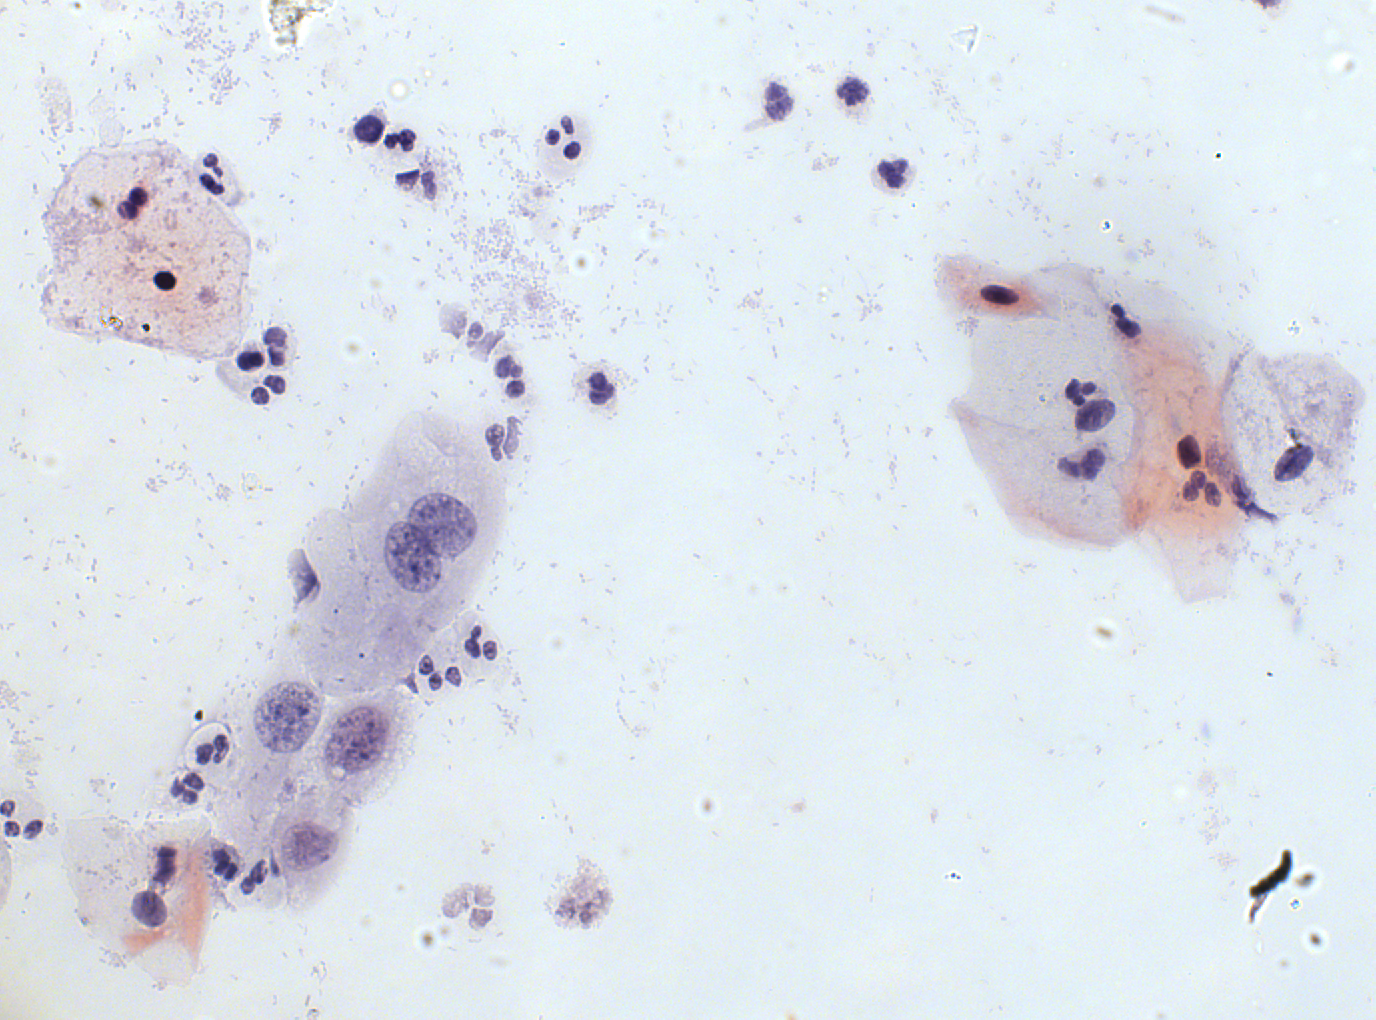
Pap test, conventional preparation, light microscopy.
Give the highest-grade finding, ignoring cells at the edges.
Low-grade (ASC-US or LSIL).
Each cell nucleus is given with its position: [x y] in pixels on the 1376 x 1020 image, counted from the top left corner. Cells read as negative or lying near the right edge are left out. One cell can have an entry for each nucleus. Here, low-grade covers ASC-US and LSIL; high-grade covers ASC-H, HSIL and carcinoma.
Low-grade (ASC-US or LSIL): [439 520]; [413 557]; [288 710]; [368 738]; [317 848]